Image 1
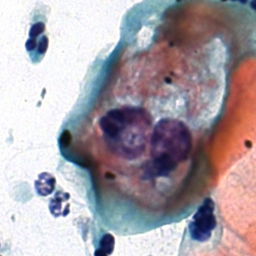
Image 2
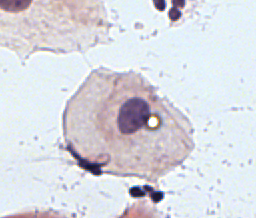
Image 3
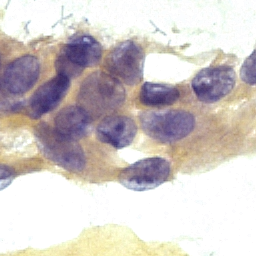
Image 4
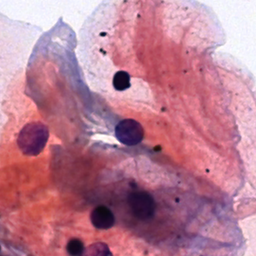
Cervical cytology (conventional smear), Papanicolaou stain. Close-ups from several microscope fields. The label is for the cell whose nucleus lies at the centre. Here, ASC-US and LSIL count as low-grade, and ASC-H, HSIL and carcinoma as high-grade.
Image 1: low-grade range, ASC-US to LSIL
Image 2: negative (NILM)
Image 3: negative (NILM)
Image 4: negative (NILM)